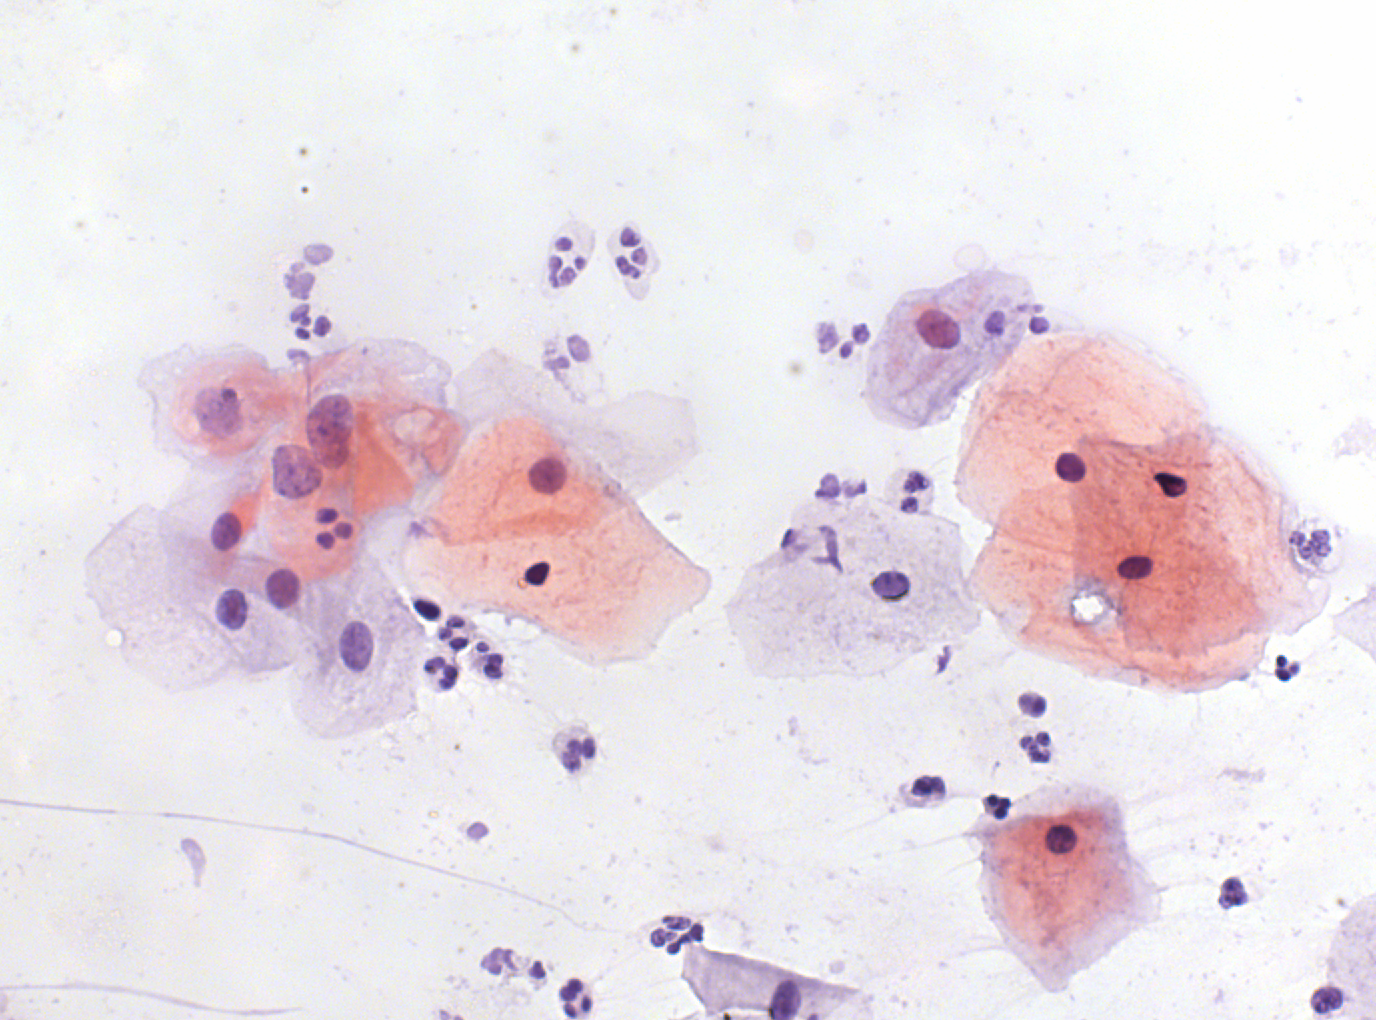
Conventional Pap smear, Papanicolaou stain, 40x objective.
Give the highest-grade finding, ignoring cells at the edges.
Atypical or low-grade squamous change (ASC-US or LSIL).
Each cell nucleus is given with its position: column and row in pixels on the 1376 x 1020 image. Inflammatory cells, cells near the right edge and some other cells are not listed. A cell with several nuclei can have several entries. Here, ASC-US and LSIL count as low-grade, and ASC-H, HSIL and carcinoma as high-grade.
NILM at column 933, row 334
Low-grade at column 223, row 419
Low-grade at column 332, row 431
NILM at column 1059, row 463
Low-grade at column 303, row 470
NILM at column 1153, row 474
NILM at column 549, row 475
NILM at column 230, row 525
NILM at column 543, row 568
NILM at column 1132, row 579
NILM at column 897, row 581
NILM at column 299, row 586
NILM at column 239, row 610
NILM at column 349, row 643
NILM at column 1047, row 827
NILM at column 795, row 988
Listed nuclei by grade: 13 NILM and 3 low-grade.